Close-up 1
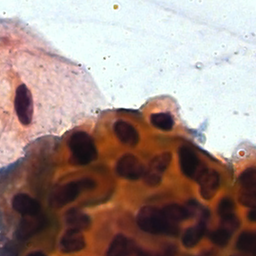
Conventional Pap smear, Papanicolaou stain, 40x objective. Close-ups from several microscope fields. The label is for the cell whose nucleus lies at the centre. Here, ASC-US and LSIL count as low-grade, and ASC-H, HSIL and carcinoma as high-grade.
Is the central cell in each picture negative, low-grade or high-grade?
Classified as low-grade (ASC-US or LSIL).
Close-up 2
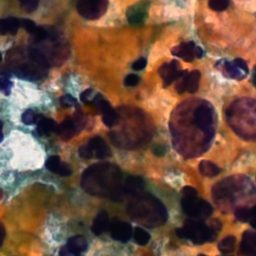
Read as high-grade (ASC-H or worse).
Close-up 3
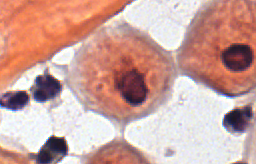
Classified as NILM.
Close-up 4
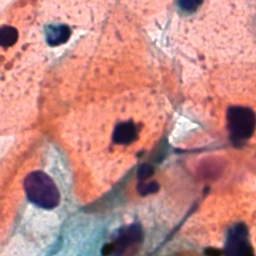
Read as NILM.
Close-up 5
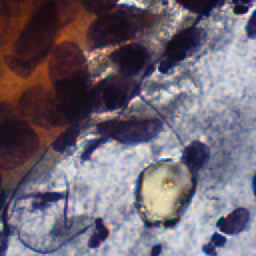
Read as high-grade (ASC-H or worse).
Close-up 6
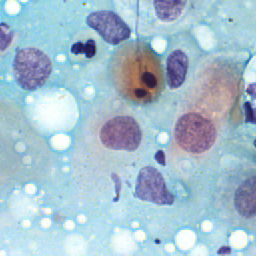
NILM.
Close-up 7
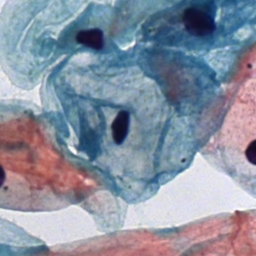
Interpretation: NILM.
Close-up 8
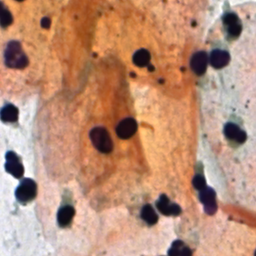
Seen here: NILM.